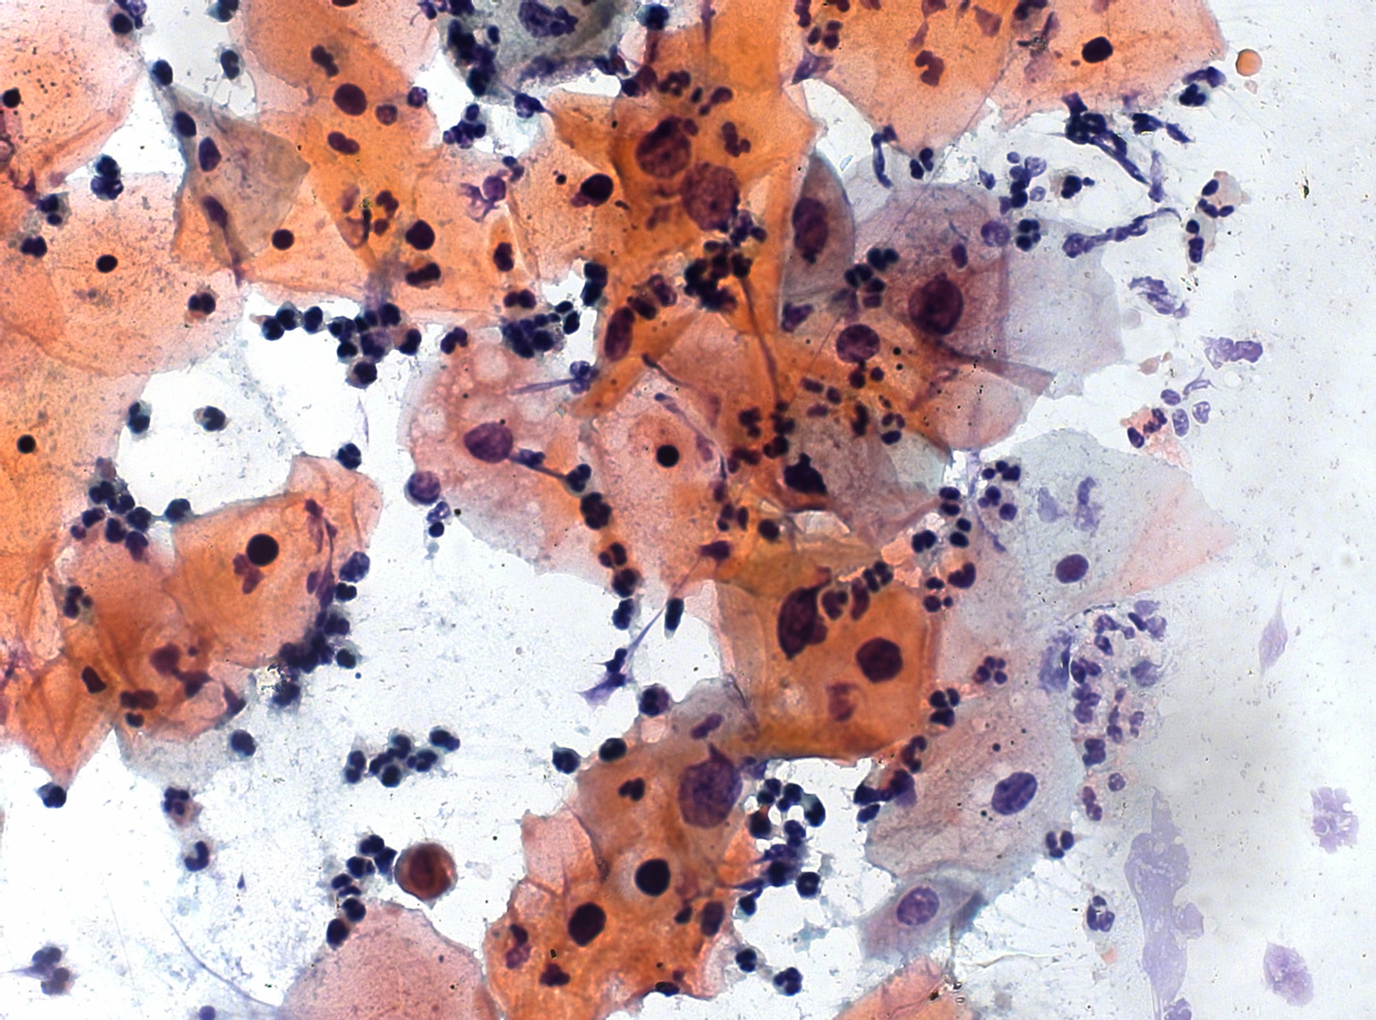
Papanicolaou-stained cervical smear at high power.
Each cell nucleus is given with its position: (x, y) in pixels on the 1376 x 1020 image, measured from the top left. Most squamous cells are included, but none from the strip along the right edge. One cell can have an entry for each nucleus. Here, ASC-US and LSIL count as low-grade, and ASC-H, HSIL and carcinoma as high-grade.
Atypical or low-grade squamous change (ASC-US or LSIL): (1097, 52); (354, 96); (665, 151); (710, 191); (812, 209); (813, 235); (939, 307); (623, 335); (855, 345); (489, 441); (806, 479); (262, 549); (793, 623); (888, 656); (712, 794); (1013, 796); (654, 873); (918, 903); (588, 919)
Negative for intraepithelial lesion or malignancy (NILM): (8, 98); (206, 152); (496, 189); (283, 236); (427, 236); (109, 262); (28, 444); (670, 452); (1073, 564); (95, 680)
Highest grade among these cells: atypical or low-grade squamous change (ASC-US or LSIL).